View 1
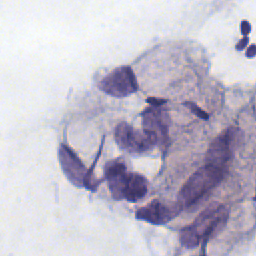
Conventional Pap smear, Papanicolaou stain, 40x objective.
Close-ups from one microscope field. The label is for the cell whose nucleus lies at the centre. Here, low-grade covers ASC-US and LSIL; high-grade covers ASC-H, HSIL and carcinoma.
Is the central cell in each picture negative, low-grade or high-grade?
Interpretation: NILM.
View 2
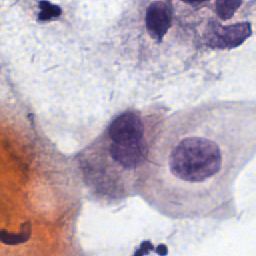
Seen here: NILM.
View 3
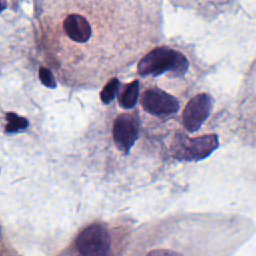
Classified as NILM.
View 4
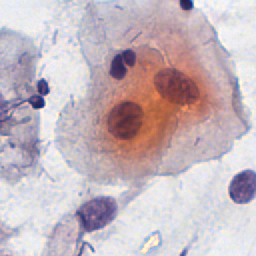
Interpretation: NILM.
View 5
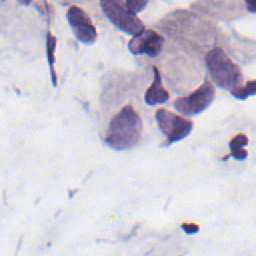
Classified as NILM.
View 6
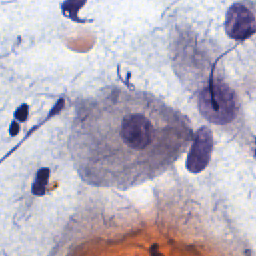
NILM.